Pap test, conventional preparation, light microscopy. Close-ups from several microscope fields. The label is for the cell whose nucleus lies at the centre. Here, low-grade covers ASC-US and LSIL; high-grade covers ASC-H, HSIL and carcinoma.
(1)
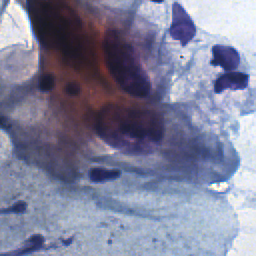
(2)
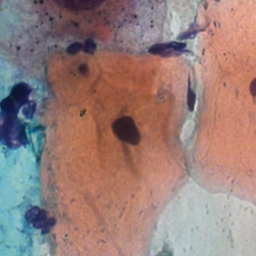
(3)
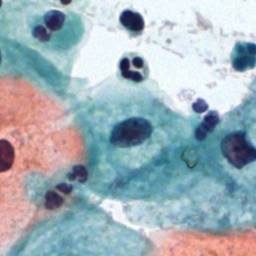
Image 1: atypical or low-grade squamous change (ASC-US or LSIL)
Image 2: negative for intraepithelial lesion or malignancy (NILM)
Image 3: negative for intraepithelial lesion or malignancy (NILM)